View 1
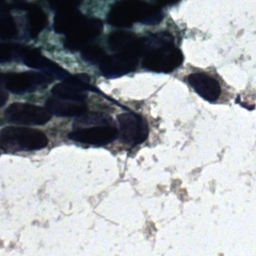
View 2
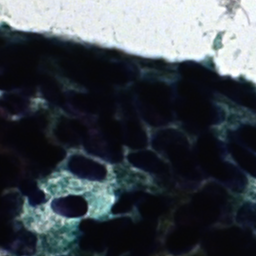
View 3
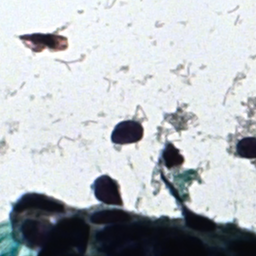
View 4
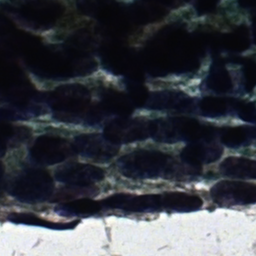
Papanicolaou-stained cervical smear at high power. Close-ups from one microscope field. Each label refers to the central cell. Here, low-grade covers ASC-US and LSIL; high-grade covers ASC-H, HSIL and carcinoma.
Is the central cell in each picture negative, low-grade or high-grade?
View 1: high-grade
View 2: high-grade
View 3: high-grade
View 4: high-grade